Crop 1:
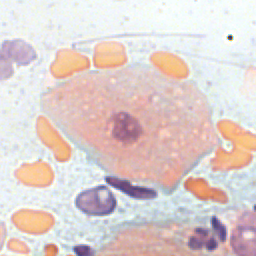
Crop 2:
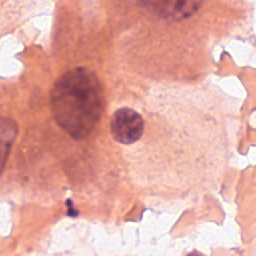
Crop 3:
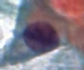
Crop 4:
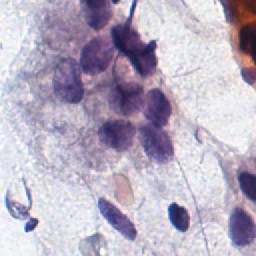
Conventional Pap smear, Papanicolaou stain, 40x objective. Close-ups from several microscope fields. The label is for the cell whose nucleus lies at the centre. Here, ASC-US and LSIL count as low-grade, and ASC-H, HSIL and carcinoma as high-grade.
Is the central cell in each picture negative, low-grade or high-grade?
Crop 1: NILM
Crop 2: NILM
Crop 3: NILM
Crop 4: NILM